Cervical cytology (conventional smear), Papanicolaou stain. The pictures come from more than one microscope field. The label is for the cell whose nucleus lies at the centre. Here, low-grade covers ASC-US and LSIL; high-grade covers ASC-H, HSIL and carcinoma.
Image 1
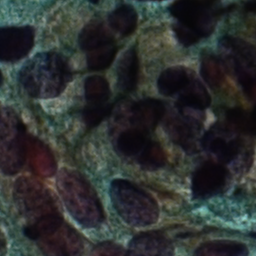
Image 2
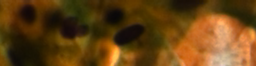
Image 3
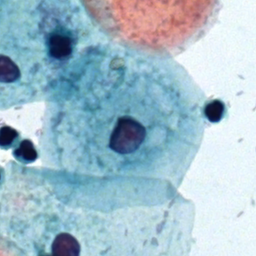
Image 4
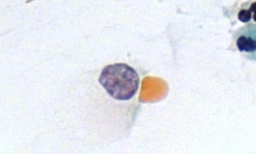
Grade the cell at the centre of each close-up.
Image 1: high-grade (ASC-H or worse)
Image 2: negative for intraepithelial lesion or malignancy (NILM)
Image 3: negative for intraepithelial lesion or malignancy (NILM)
Image 4: negative for intraepithelial lesion or malignancy (NILM)